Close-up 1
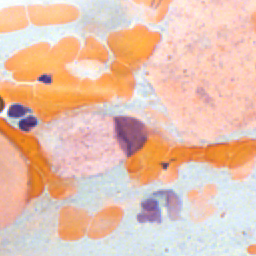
Pap test, conventional preparation, light microscopy.
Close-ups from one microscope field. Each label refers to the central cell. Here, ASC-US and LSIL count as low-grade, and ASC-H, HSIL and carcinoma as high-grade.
Seen here: negative for intraepithelial lesion or malignancy (NILM).
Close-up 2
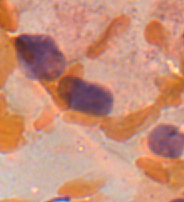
Negative for intraepithelial lesion or malignancy (NILM).
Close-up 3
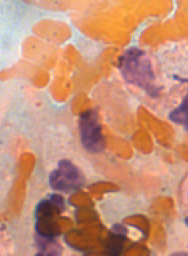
Classified as negative for intraepithelial lesion or malignancy (NILM).
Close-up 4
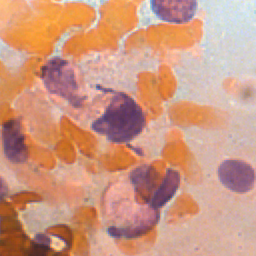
Read as negative for intraepithelial lesion or malignancy (NILM).